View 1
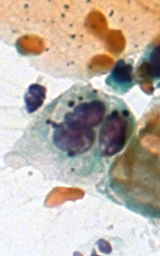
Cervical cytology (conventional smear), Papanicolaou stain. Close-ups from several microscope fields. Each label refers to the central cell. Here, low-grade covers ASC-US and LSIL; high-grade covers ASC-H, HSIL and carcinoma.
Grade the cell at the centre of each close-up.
Classified as high-grade range, ASC-H to squamous cell carcinoma.
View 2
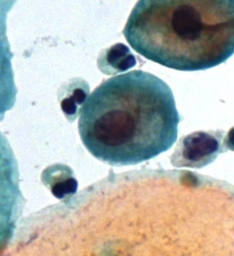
Classified as negative (NILM).
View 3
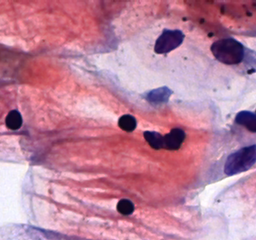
Classified as negative (NILM).
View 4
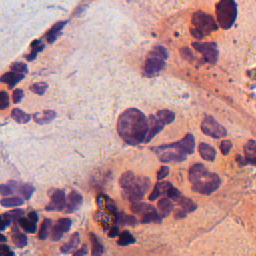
Interpretation: negative (NILM).
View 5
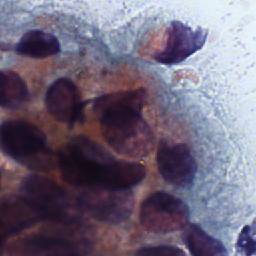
High-grade range, ASC-H to squamous cell carcinoma.
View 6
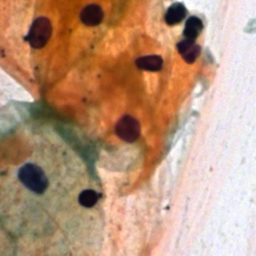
Seen here: negative (NILM).